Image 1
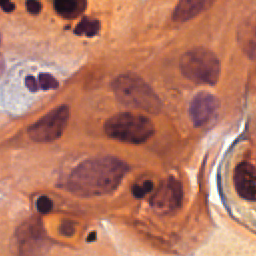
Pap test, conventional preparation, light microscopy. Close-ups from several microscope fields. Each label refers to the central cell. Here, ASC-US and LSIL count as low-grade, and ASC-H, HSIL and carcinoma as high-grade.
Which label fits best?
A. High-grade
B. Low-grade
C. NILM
B. Low-grade
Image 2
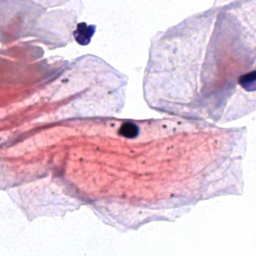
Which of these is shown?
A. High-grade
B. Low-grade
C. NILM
C. NILM